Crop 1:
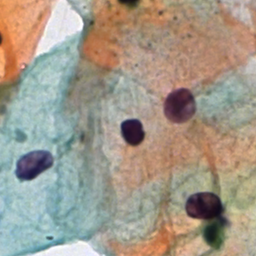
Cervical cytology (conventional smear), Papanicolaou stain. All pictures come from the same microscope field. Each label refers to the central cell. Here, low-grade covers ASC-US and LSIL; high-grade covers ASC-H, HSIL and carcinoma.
Classified as NILM.
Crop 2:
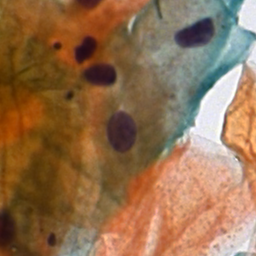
Interpretation: NILM.
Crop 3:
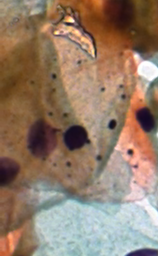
Classified as NILM.
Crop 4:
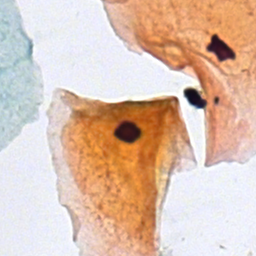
NILM.